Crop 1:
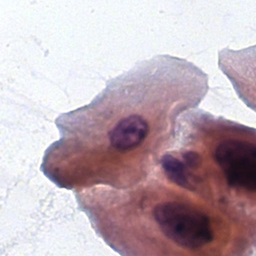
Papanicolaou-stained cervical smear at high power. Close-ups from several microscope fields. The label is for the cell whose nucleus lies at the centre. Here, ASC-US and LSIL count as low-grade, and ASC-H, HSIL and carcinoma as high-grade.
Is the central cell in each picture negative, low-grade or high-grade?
Interpretation: NILM.
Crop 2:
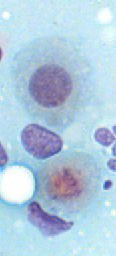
NILM.
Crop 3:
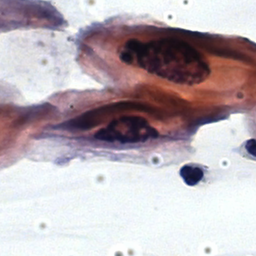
Classified as low-grade.
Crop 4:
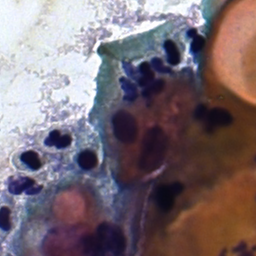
NILM.
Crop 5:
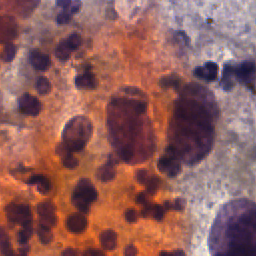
Classified as low-grade.